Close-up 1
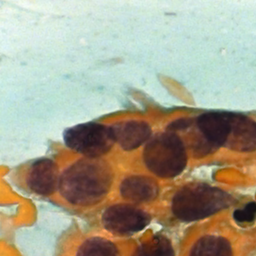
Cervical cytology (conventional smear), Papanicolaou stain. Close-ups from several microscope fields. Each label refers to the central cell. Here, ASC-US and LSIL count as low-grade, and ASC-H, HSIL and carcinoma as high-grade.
{"grade": "high-grade"}
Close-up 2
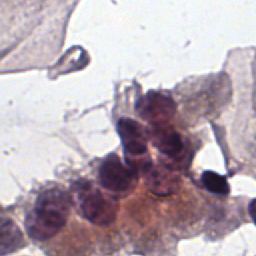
{"grade": "NILM"}